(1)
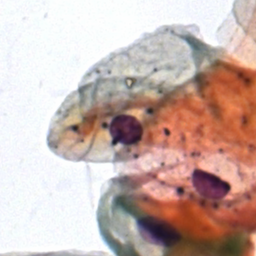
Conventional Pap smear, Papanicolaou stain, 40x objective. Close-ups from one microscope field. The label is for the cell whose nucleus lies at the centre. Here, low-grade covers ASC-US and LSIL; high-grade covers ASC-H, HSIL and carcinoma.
Grade: NILM
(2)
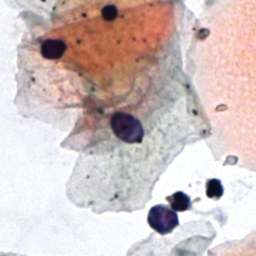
Grade: NILM
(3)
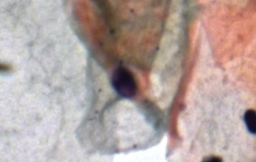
Grade: NILM
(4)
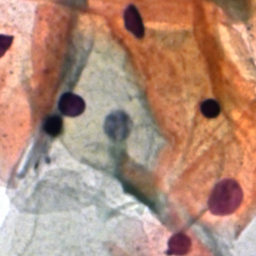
Grade: NILM